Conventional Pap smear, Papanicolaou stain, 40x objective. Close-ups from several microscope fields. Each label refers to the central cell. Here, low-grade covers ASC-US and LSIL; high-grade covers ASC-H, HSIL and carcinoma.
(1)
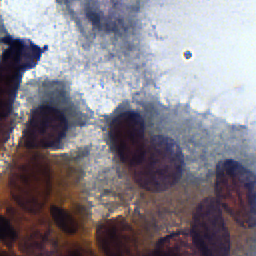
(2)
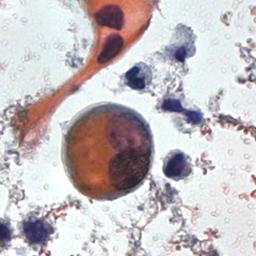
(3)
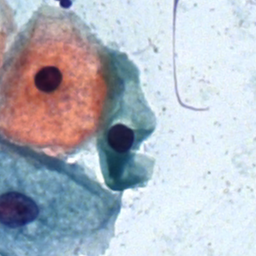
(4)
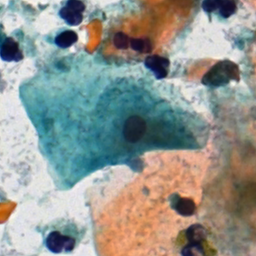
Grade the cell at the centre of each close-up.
Image 1: high-grade squamous abnormality (ASC-H, HSIL or carcinoma)
Image 2: atypical or low-grade squamous change (ASC-US or LSIL)
Image 3: NILM
Image 4: NILM